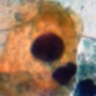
Conventional Pap smear, Papanicolaou stain, 40x objective.
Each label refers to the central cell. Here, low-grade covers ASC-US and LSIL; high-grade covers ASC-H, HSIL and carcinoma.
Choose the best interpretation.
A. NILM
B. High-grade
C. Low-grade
A. NILM